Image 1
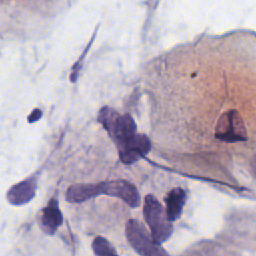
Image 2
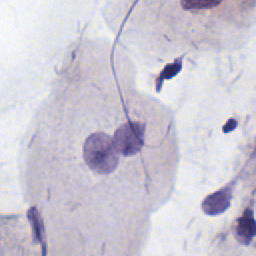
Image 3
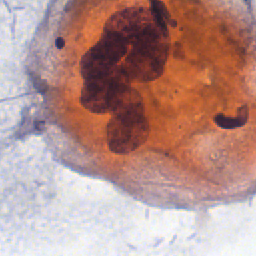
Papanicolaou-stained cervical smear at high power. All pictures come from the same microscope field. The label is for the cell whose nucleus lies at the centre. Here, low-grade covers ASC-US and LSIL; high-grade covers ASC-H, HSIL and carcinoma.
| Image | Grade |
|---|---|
| 1 | negative (NILM) |
| 2 | negative (NILM) |
| 3 | low-grade range, ASC-US to LSIL |